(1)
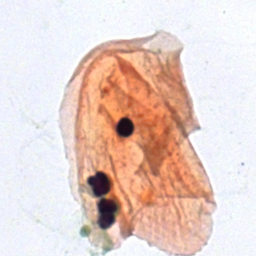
Pap test, conventional preparation, light microscopy.
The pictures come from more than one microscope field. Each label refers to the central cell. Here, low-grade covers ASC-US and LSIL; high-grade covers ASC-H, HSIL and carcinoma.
Read as negative (NILM).
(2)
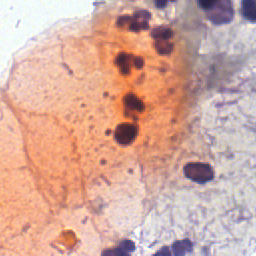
Classified as negative (NILM).
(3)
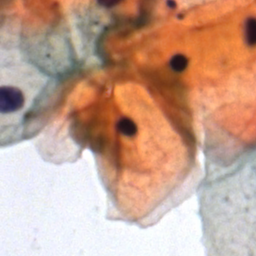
Negative (NILM).
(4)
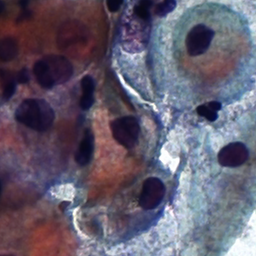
Seen here: negative (NILM).